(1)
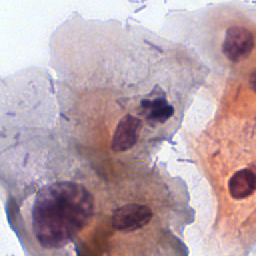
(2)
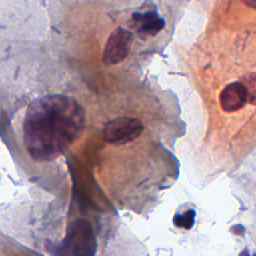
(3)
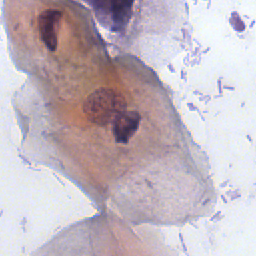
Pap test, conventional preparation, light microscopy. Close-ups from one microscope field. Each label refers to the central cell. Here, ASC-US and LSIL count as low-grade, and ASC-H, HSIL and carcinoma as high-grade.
Image 1: negative (NILM)
Image 2: negative (NILM)
Image 3: negative (NILM)